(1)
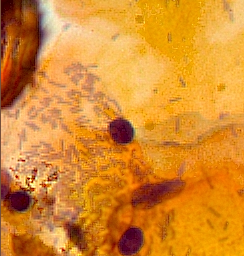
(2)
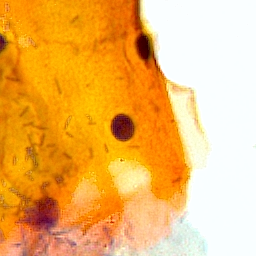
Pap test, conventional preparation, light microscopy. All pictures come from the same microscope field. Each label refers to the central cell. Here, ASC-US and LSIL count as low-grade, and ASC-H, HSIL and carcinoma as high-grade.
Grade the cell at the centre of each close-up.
Image 1: negative for intraepithelial lesion or malignancy (NILM)
Image 2: negative for intraepithelial lesion or malignancy (NILM)